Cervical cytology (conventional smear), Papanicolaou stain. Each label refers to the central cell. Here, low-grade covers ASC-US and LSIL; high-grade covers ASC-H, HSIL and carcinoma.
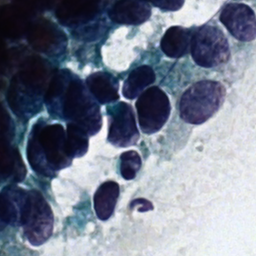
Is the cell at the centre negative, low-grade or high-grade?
Seen here: high-grade range, ASC-H to squamous cell carcinoma.